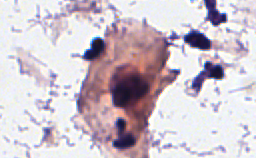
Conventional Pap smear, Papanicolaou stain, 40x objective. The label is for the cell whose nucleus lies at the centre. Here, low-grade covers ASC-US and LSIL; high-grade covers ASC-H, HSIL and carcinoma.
Read as negative for intraepithelial lesion or malignancy (NILM).